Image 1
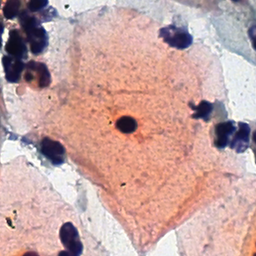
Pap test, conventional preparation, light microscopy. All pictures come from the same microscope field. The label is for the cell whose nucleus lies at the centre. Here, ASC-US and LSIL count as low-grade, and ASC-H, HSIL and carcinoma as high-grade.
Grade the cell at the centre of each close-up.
Read as NILM.
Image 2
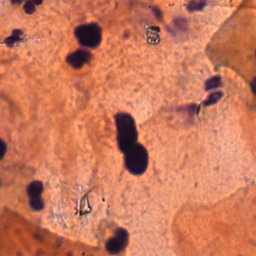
Classified as NILM.
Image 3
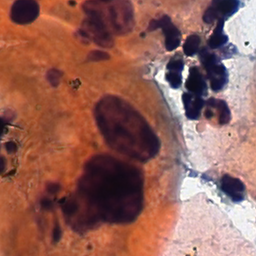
Seen here: atypical or low-grade squamous change (ASC-US or LSIL).
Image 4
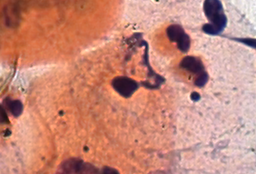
Seen here: NILM.
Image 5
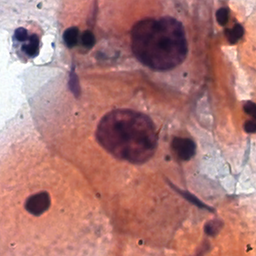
Read as atypical or low-grade squamous change (ASC-US or LSIL).
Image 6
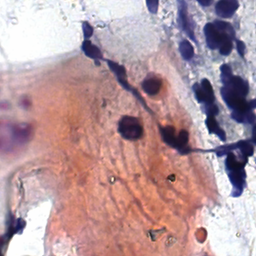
Read as NILM.